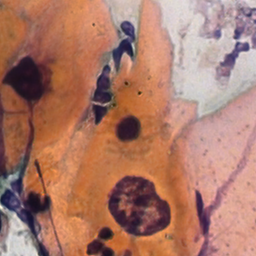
Conventional Pap smear, Papanicolaou stain, 40x objective.
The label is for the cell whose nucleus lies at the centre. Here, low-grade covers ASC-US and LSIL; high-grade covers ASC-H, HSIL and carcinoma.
Grade: negative for intraepithelial lesion or malignancy (NILM)